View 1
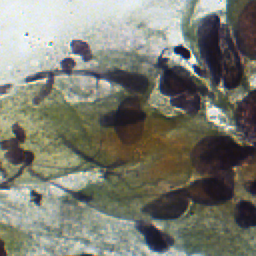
Conventional Pap smear, Papanicolaou stain, 40x objective.
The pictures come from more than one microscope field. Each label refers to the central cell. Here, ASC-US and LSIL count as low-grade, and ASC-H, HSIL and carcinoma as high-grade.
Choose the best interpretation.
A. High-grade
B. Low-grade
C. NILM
C. NILM
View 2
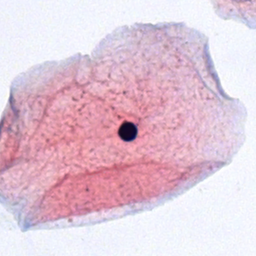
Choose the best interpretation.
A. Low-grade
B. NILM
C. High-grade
B. NILM